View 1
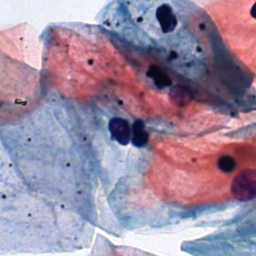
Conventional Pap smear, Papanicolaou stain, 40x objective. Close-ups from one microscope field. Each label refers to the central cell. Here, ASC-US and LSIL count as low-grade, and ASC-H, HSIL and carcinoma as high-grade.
{"grade": "NILM"}
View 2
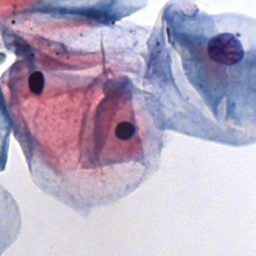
{"grade": "NILM"}